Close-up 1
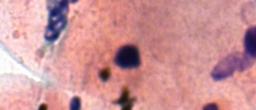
Cervical cytology (conventional smear), Papanicolaou stain.
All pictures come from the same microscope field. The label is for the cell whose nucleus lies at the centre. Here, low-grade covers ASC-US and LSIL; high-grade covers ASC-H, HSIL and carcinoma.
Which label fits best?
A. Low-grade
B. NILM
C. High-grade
B. NILM
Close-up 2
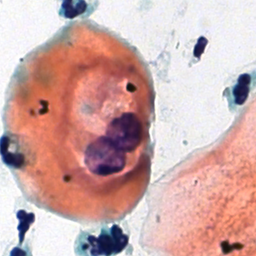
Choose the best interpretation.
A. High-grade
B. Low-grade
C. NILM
B. Low-grade
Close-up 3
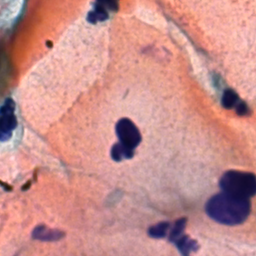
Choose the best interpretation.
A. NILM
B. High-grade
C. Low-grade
A. NILM